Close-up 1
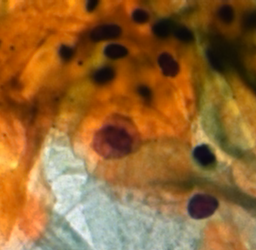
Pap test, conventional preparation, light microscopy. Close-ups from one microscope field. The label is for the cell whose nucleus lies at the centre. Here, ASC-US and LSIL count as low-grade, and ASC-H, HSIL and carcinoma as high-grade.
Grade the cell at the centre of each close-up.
Negative (NILM).
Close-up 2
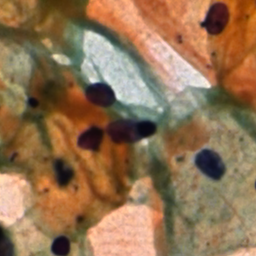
Negative (NILM).
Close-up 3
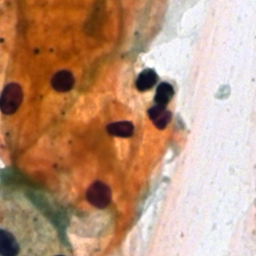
Interpretation: negative (NILM).
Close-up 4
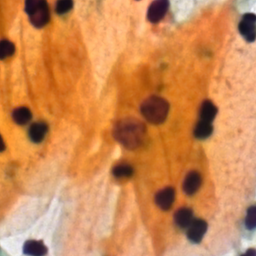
Read as negative (NILM).